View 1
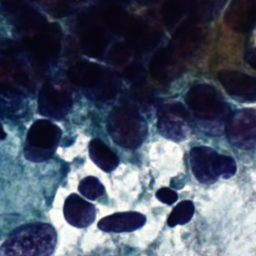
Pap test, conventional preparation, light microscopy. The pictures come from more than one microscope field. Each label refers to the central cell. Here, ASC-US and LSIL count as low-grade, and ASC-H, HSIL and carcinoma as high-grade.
Seen here: high-grade squamous abnormality (ASC-H, HSIL or carcinoma).
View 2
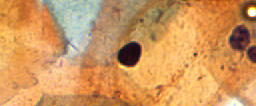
Seen here: negative for intraepithelial lesion or malignancy (NILM).